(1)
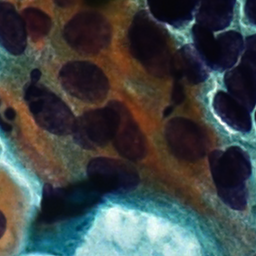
Pap test, conventional preparation, light microscopy.
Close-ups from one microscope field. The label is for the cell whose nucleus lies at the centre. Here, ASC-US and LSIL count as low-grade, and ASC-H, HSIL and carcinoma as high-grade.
Grade: high-grade squamous abnormality (ASC-H, HSIL or carcinoma)
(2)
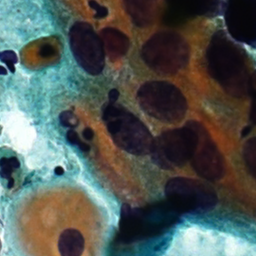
Grade: high-grade squamous abnormality (ASC-H, HSIL or carcinoma)
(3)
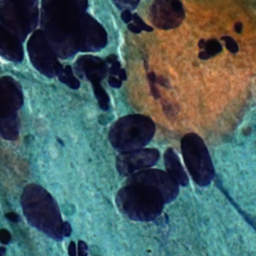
Grade: high-grade squamous abnormality (ASC-H, HSIL or carcinoma)
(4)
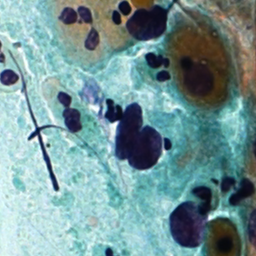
Grade: high-grade squamous abnormality (ASC-H, HSIL or carcinoma)
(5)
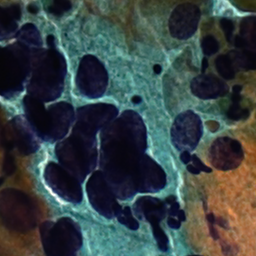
Grade: high-grade squamous abnormality (ASC-H, HSIL or carcinoma)